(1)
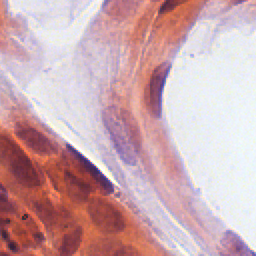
Cervical cytology (conventional smear), Papanicolaou stain.
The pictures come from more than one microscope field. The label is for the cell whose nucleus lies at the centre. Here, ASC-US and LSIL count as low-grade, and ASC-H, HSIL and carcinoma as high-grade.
Grade: atypical or low-grade squamous change (ASC-US or LSIL)
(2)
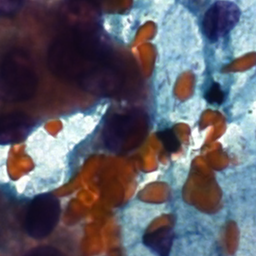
Grade: high-grade squamous abnormality (ASC-H, HSIL or carcinoma)
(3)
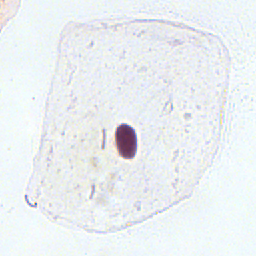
Grade: NILM
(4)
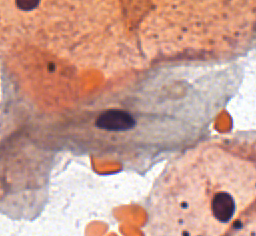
Grade: NILM